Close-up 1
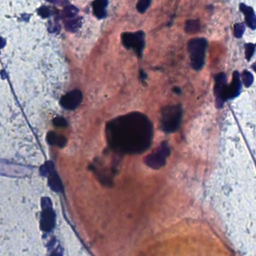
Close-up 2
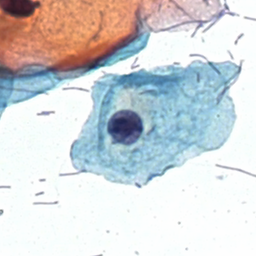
Cervical cytology (conventional smear), Papanicolaou stain.
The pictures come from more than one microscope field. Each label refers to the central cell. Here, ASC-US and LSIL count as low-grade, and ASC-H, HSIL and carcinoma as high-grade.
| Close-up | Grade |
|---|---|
| 1 | low-grade (ASC-US or LSIL) |
| 2 | negative (NILM) |